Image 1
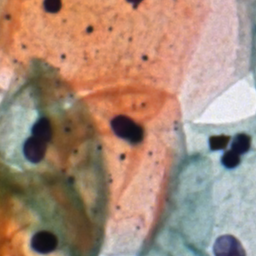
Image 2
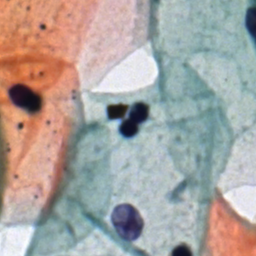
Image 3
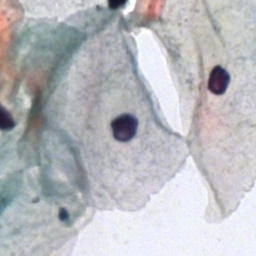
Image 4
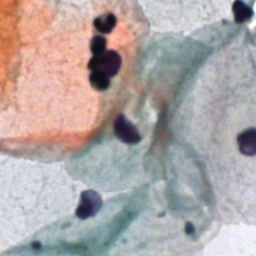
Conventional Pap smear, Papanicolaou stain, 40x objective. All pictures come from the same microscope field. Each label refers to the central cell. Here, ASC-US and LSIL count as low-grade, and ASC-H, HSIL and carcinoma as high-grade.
{"image_1": "NILM", "image_2": "NILM", "image_3": "NILM", "image_4": "NILM"}